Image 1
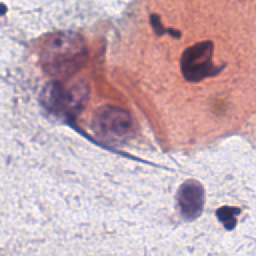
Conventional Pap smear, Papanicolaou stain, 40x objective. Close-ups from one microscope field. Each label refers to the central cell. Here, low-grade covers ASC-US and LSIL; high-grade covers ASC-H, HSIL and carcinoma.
Grade: low-grade
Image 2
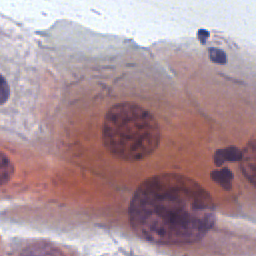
Grade: low-grade